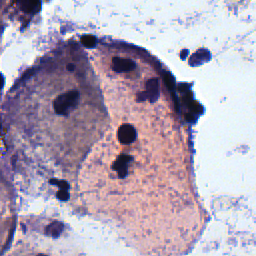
Cervical cytology (conventional smear), Papanicolaou stain.
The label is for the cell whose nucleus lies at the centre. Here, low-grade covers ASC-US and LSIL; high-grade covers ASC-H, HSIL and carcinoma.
Classified as negative for intraepithelial lesion or malignancy (NILM).